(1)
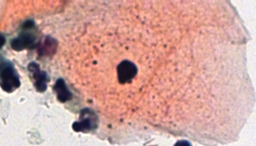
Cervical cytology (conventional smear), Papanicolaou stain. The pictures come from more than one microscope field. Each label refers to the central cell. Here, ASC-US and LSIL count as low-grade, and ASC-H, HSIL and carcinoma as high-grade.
Read as negative for intraepithelial lesion or malignancy (NILM).
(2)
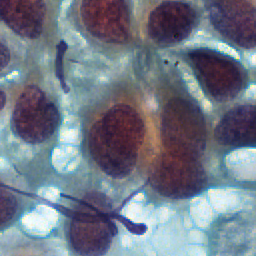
Read as high-grade (ASC-H or worse).
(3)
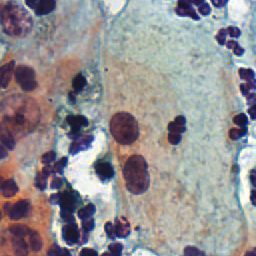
Classified as negative for intraepithelial lesion or malignancy (NILM).
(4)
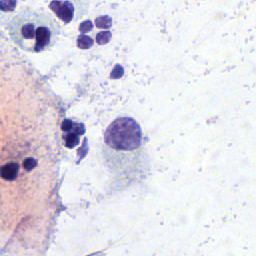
Seen here: negative for intraepithelial lesion or malignancy (NILM).
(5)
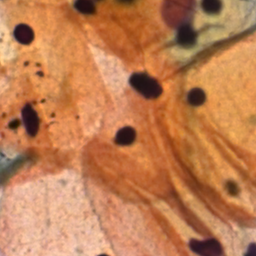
Seen here: negative for intraepithelial lesion or malignancy (NILM).
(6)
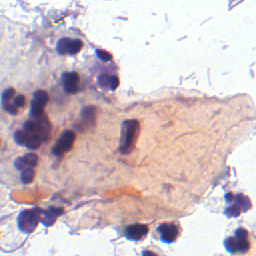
Seen here: negative for intraepithelial lesion or malignancy (NILM).